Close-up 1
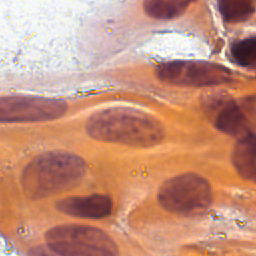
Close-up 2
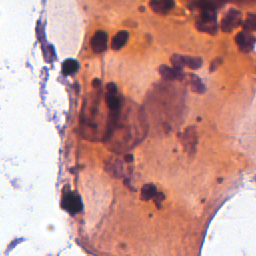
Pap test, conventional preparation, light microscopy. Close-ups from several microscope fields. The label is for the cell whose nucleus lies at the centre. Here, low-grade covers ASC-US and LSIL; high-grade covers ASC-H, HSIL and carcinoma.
{"close-up_1": "low-grade", "close-up_2": "low-grade"}